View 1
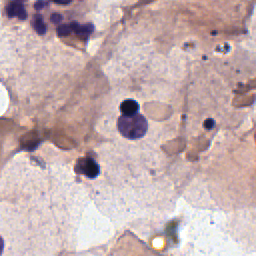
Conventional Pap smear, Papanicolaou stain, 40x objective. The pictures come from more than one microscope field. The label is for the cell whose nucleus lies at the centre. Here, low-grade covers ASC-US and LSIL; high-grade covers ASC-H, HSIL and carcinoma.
Read as negative for intraepithelial lesion or malignancy (NILM).
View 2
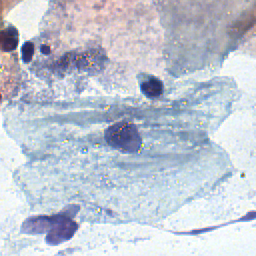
Seen here: negative for intraepithelial lesion or malignancy (NILM).